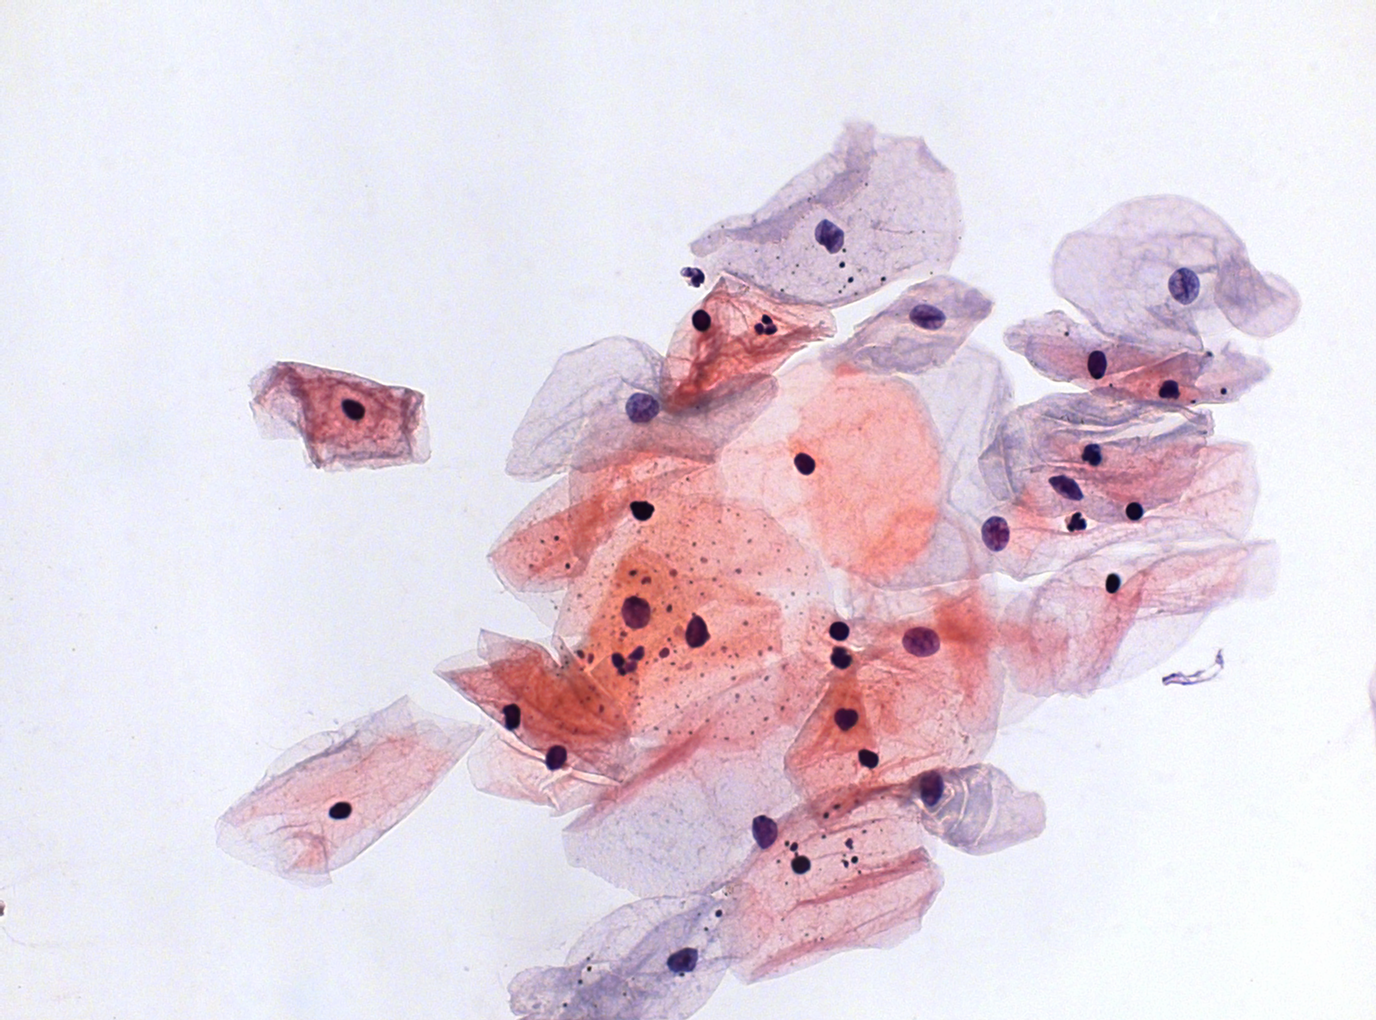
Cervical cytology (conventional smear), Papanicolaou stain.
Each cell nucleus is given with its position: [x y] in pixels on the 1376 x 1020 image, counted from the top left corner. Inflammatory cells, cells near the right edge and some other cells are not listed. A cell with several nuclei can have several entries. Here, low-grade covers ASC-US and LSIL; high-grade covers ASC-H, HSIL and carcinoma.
- [837 235]: NILM
- [1192 285]: NILM
- [707 317]: NILM
- [938 325]: NILM
- [1094 368]: NILM
- [1164 385]: NILM
- [648 400]: NILM
- [355 401]: NILM
- [805 456]: NILM
- [1064 491]: NILM
- [647 506]: NILM
- [1129 523]: NILM
- [1002 533]: NILM
- [1117 583]: NILM
- [642 614]: NILM
- [837 625]: NILM
- [695 634]: NILM
- [918 647]: NILM
- [517 712]: NILM
- [843 716]: NILM
- [555 752]: NILM
- [864 762]: NILM
- [924 779]: NILM
- [340 799]: NILM
- [764 822]: NILM
- [799 860]: NILM
- [692 955]: NILM
Listed nuclei by grade: 27 NILM.
Highest grade among these cells: negative for intraepithelial lesion or malignancy (NILM).